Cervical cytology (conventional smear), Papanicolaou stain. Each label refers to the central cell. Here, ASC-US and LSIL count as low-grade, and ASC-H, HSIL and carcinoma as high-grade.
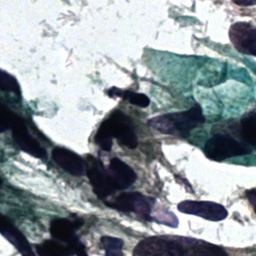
Grade: high-grade range, ASC-H to squamous cell carcinoma